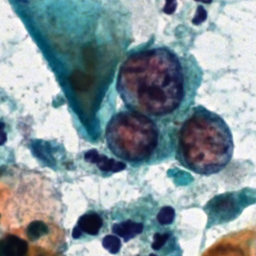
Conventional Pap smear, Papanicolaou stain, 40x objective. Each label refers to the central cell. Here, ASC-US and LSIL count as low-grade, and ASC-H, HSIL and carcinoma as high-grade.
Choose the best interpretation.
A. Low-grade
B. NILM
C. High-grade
C. High-grade